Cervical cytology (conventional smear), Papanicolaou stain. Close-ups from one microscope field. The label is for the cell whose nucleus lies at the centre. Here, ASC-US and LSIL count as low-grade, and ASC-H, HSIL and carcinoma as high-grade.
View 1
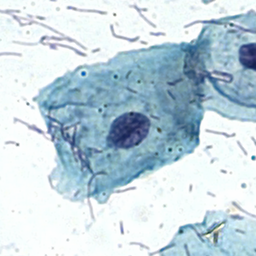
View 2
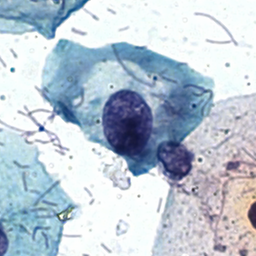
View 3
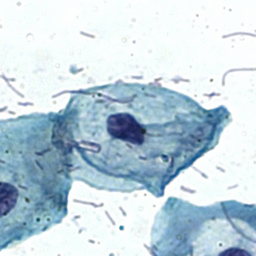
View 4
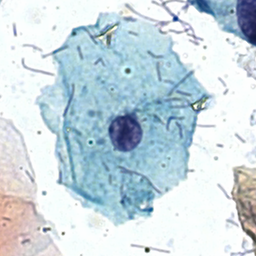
View 1: NILM
View 2: low-grade
View 3: NILM
View 4: NILM